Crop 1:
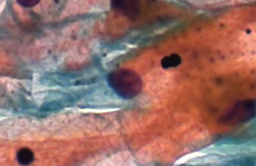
Conventional Pap smear, Papanicolaou stain, 40x objective.
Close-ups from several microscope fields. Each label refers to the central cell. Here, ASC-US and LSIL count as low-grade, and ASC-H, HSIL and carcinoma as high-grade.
Interpretation: negative (NILM).
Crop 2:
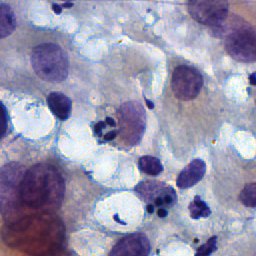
Read as negative (NILM).
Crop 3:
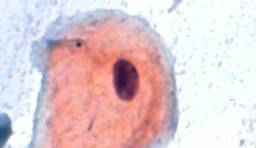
Seen here: negative (NILM).
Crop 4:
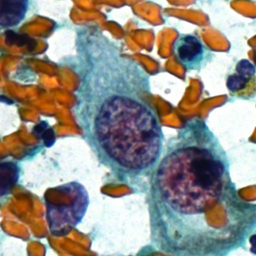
Seen here: high-grade squamous abnormality (ASC-H, HSIL or carcinoma).
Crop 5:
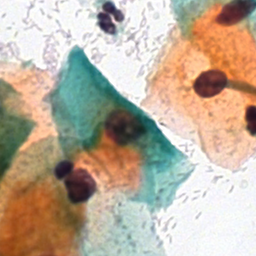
Read as negative (NILM).